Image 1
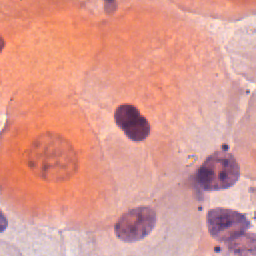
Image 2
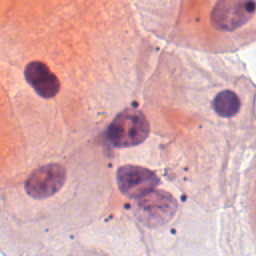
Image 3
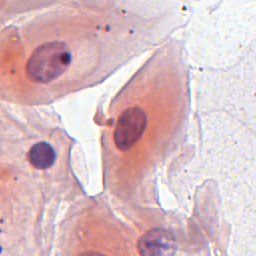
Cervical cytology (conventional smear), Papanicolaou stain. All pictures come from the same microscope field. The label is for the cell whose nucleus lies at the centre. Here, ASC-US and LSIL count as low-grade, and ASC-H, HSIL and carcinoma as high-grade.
Image 1: negative (NILM)
Image 2: atypical or low-grade squamous change (ASC-US or LSIL)
Image 3: negative (NILM)